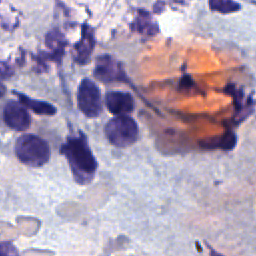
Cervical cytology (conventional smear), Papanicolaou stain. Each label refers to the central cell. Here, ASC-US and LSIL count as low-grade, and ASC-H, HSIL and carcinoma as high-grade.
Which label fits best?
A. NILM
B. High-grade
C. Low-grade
A. NILM